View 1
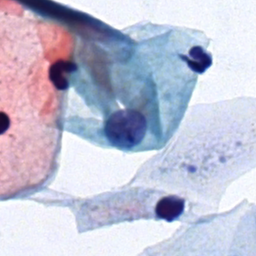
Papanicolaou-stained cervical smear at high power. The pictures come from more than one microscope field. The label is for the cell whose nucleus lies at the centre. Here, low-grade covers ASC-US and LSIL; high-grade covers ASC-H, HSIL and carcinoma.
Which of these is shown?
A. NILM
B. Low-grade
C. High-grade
A. NILM
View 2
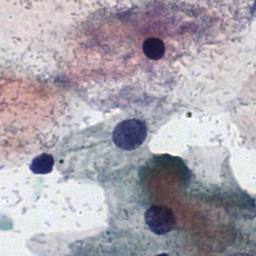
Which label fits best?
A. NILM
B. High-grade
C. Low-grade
A. NILM